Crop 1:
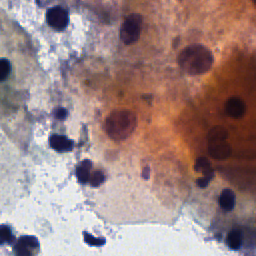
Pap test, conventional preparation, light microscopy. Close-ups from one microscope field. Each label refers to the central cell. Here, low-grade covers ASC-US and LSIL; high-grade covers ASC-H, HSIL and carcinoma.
Interpretation: negative for intraepithelial lesion or malignancy (NILM).
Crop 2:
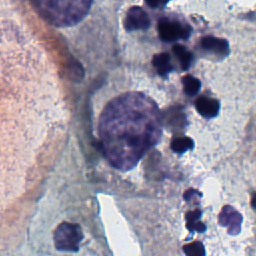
Classified as atypical or low-grade squamous change (ASC-US or LSIL).
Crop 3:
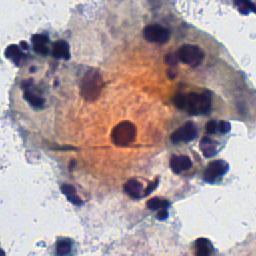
Classified as negative for intraepithelial lesion or malignancy (NILM).
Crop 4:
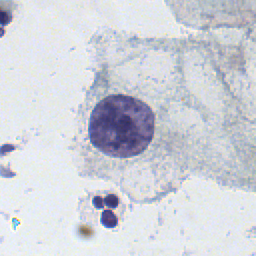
Interpretation: atypical or low-grade squamous change (ASC-US or LSIL).